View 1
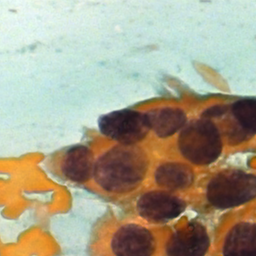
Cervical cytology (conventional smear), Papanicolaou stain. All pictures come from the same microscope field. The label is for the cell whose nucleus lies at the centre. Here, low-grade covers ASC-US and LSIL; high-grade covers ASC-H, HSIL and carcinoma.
{"grade": "high-grade"}
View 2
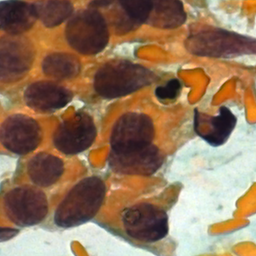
{"grade": "high-grade"}
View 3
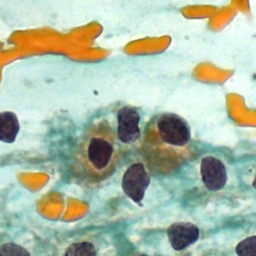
{"grade": "high-grade"}
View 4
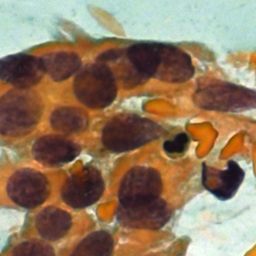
{"grade": "high-grade"}
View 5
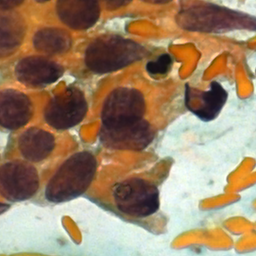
{"grade": "high-grade"}